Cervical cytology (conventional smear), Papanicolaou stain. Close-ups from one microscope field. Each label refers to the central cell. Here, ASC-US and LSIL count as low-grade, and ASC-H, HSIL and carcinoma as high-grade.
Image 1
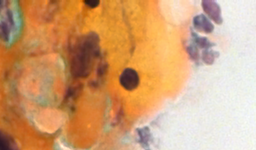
Interpretation: negative (NILM).
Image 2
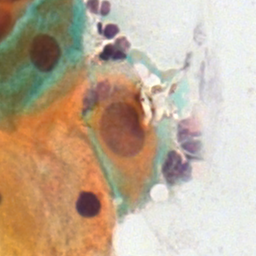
Seen here: high-grade.
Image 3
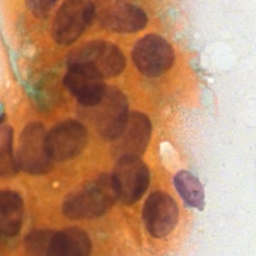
Classified as high-grade.
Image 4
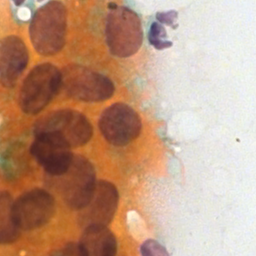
Read as high-grade.